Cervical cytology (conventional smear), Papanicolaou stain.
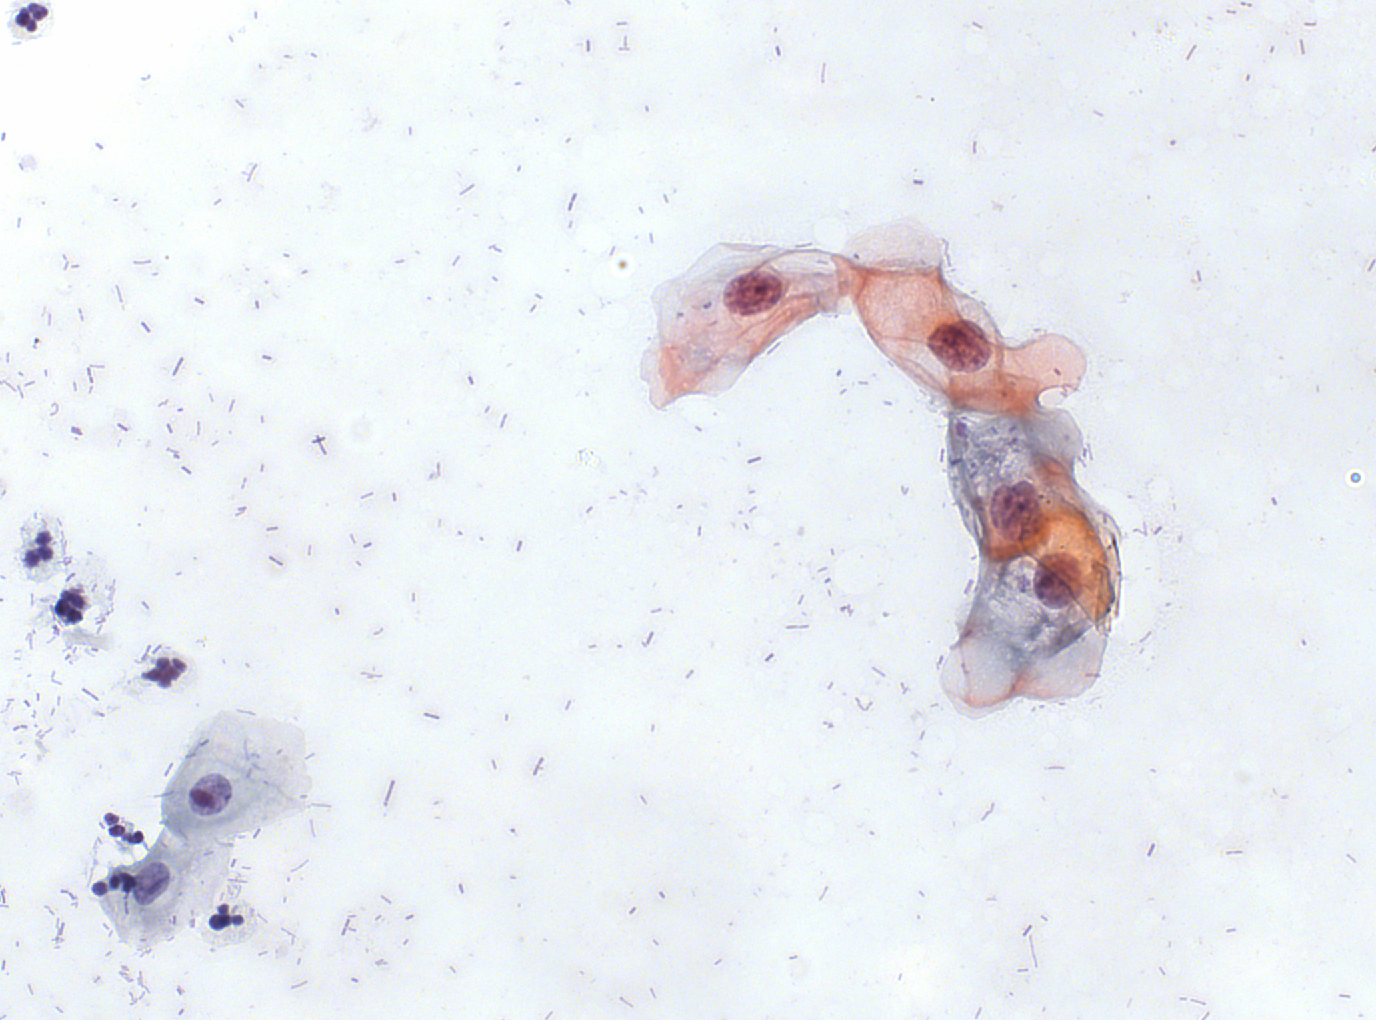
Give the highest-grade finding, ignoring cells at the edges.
Low-grade (ASC-US or LSIL).
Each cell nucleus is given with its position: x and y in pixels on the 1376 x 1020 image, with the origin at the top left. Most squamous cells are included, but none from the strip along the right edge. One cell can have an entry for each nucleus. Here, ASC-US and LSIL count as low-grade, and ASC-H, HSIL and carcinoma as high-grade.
- x=753, y=293: low-grade
- x=968, y=353: low-grade
- x=1014, y=514: low-grade
- x=1060, y=580: low-grade
- x=212, y=795: NILM
- x=149, y=886: NILM